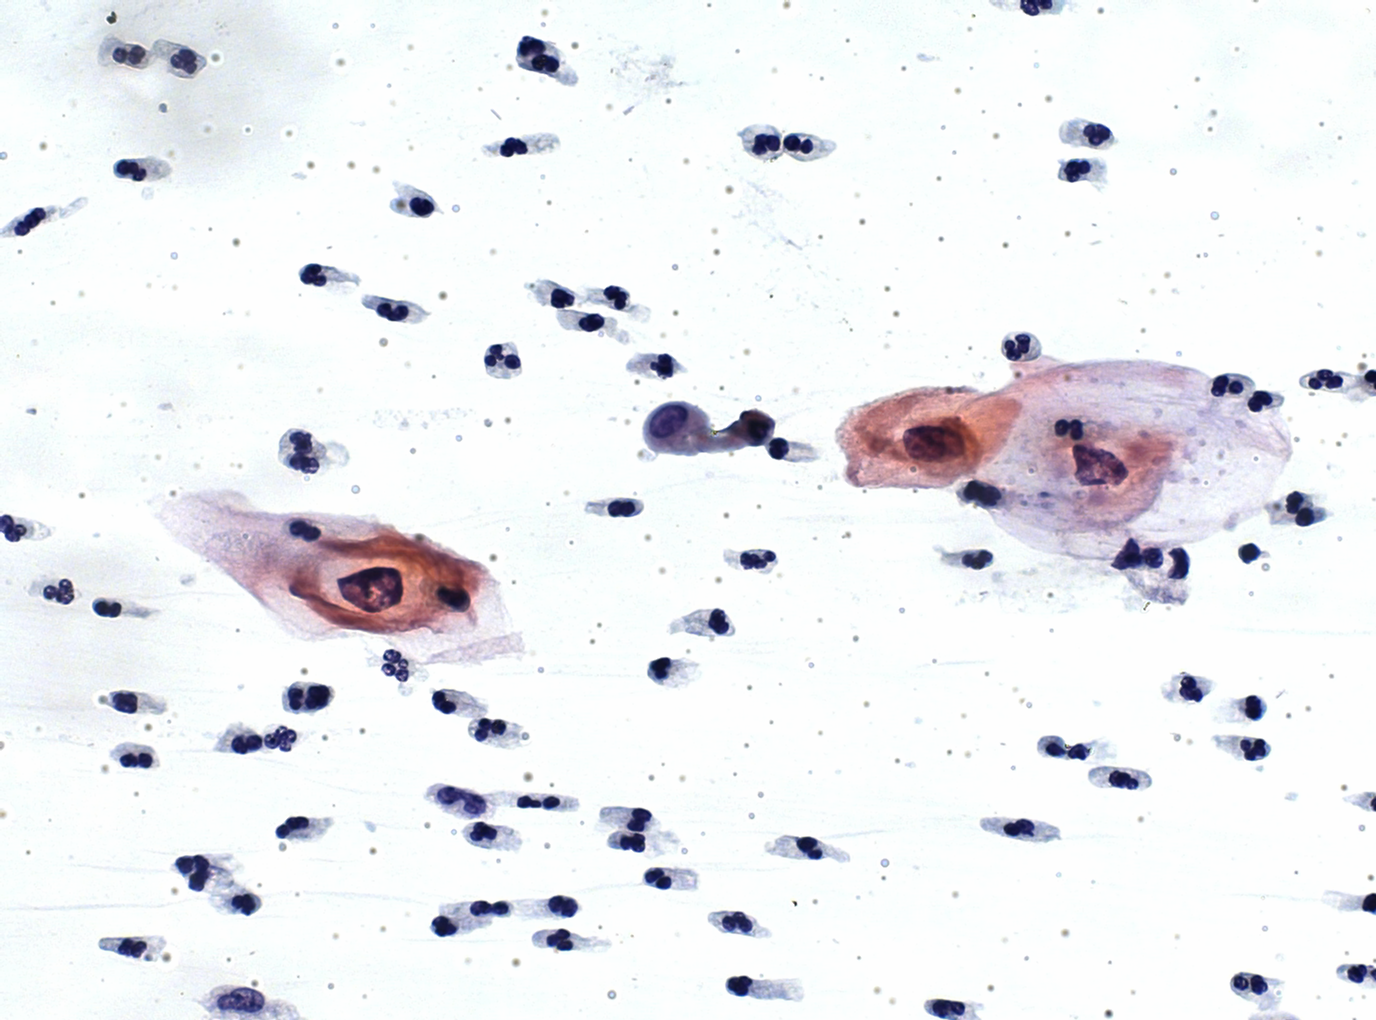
Pap test, conventional preparation, light microscopy.
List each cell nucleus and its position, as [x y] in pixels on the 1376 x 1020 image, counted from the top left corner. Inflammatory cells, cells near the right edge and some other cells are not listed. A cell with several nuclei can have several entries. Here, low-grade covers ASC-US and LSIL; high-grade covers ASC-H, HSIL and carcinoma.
Low-grade (ASC-US or LSIL): [928 442]; [1100 462]; [370 587]
Negative for intraepithelial lesion or malignancy (NILM): [670 418]
Highest grade among these cells: atypical or low-grade squamous change (ASC-US or LSIL).